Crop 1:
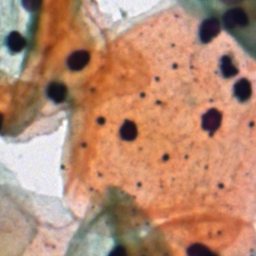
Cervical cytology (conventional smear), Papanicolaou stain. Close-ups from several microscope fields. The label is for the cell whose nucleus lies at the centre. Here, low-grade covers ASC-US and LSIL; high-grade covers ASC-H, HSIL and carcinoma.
Interpretation: NILM.
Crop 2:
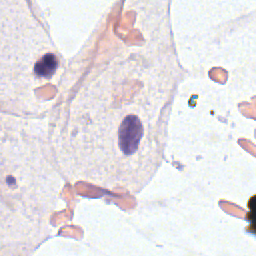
Interpretation: NILM.
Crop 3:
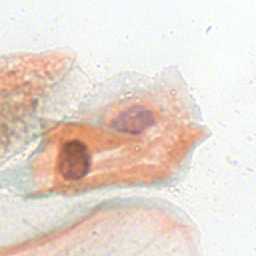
NILM.
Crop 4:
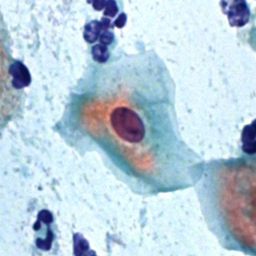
Seen here: NILM.
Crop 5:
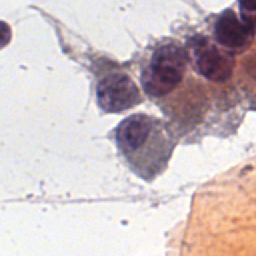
NILM.
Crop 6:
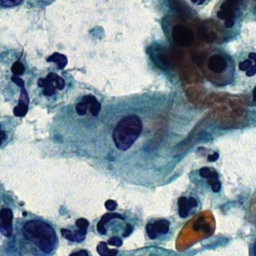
Interpretation: atypical or low-grade squamous change (ASC-US or LSIL).
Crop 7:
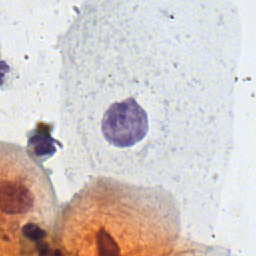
Classified as NILM.
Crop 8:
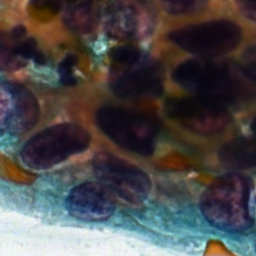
Classified as high-grade squamous abnormality (ASC-H, HSIL or carcinoma).